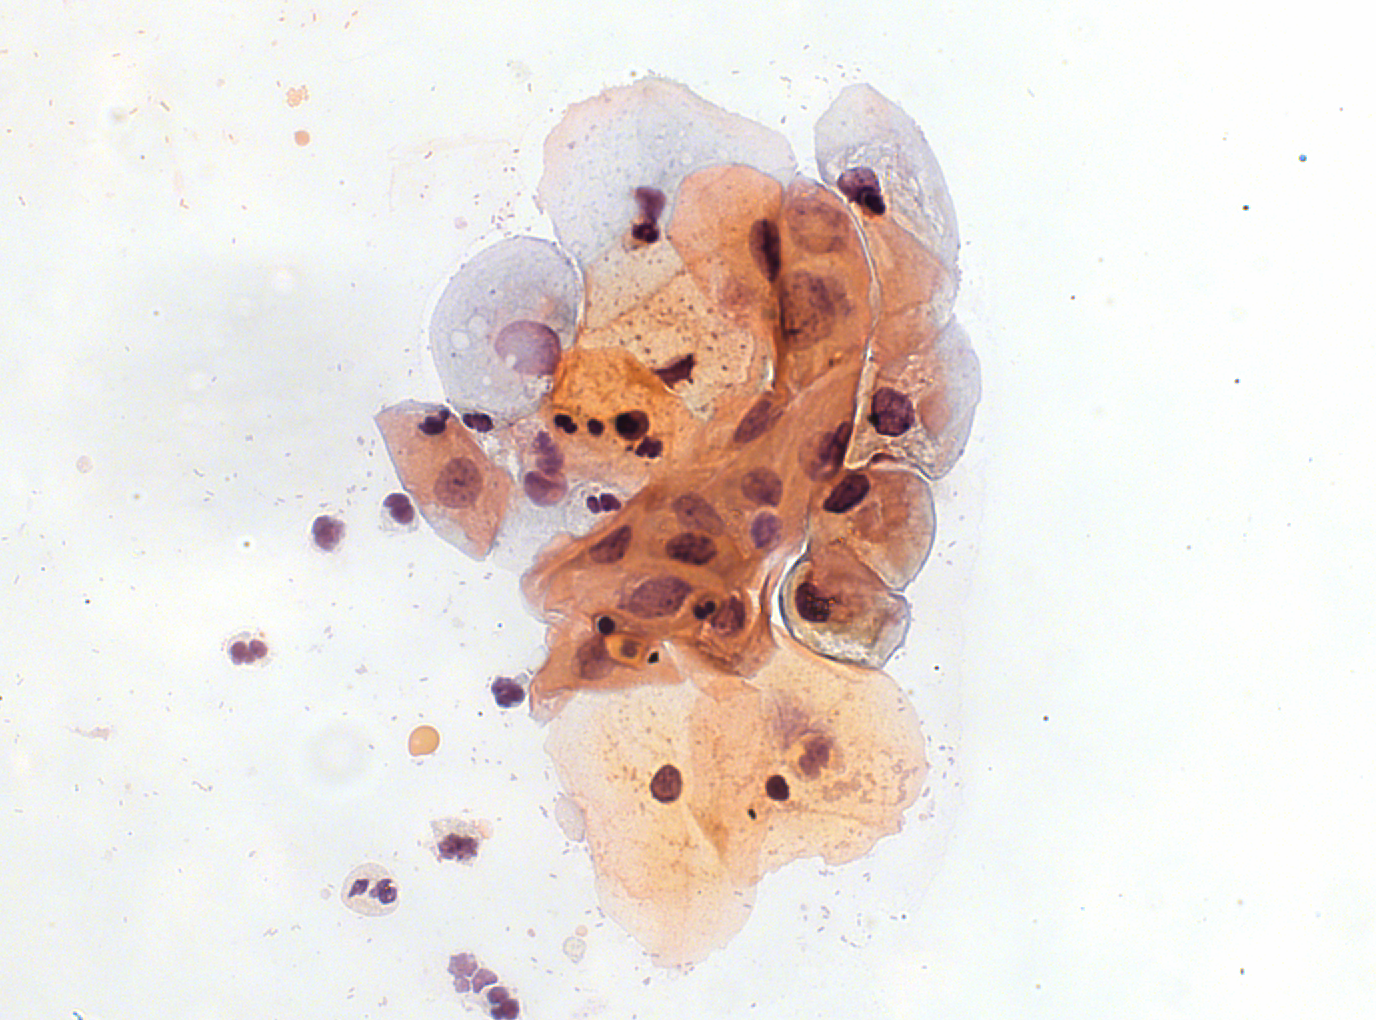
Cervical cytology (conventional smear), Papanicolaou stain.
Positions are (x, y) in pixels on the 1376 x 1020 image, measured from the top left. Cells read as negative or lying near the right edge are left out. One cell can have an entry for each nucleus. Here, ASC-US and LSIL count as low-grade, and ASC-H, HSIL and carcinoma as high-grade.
1. Low-grade: (862, 182)
2. Low-grade: (817, 229)
3. Low-grade: (769, 247)
4. Low-grade: (803, 310)
5. Low-grade: (529, 348)
6. Low-grade: (892, 412)
7. Low-grade: (762, 417)
8. Low-grade: (827, 453)
9. Low-grade: (452, 481)
10. Low-grade: (763, 486)
11. Low-grade: (847, 494)
12. Low-grade: (699, 514)
13. Low-grade: (768, 530)
14. Low-grade: (614, 543)
15. Low-grade: (690, 549)
16. Low-grade: (659, 597)
17. Low-grade: (730, 619)
18. Low-grade: (594, 661)
Most severe finding listed: atypical or low-grade squamous change (ASC-US or LSIL).